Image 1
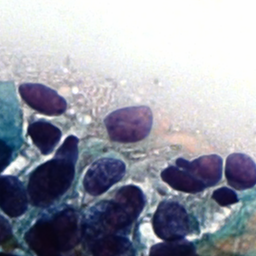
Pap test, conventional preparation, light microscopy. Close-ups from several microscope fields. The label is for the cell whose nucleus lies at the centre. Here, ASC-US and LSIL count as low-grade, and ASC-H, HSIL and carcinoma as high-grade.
Grade: high-grade
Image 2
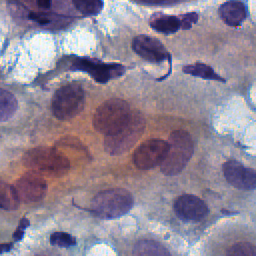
Grade: negative (NILM)